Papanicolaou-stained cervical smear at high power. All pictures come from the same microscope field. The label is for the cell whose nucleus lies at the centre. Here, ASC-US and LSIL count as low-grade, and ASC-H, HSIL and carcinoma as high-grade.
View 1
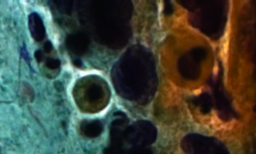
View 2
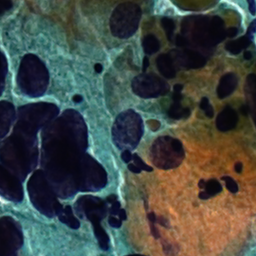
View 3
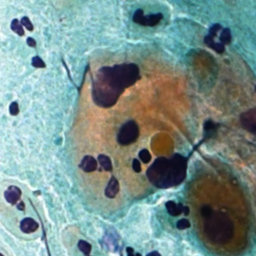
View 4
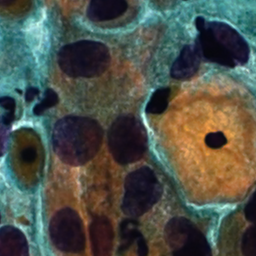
View 1: high-grade (ASC-H or worse)
View 2: high-grade (ASC-H or worse)
View 3: NILM
View 4: high-grade (ASC-H or worse)